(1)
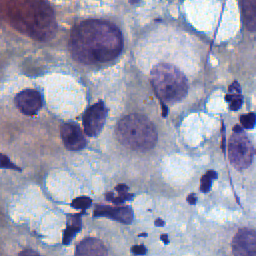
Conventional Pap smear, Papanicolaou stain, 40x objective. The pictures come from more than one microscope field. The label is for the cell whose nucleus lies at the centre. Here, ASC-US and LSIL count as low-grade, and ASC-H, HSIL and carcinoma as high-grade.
Grade: negative for intraepithelial lesion or malignancy (NILM)
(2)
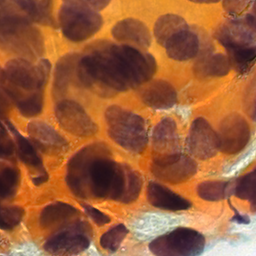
Grade: high-grade
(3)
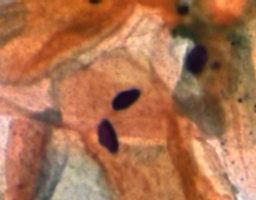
Grade: negative for intraepithelial lesion or malignancy (NILM)
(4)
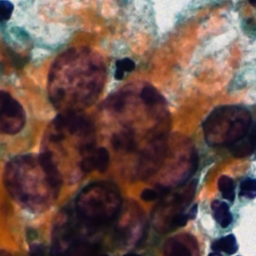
Grade: high-grade
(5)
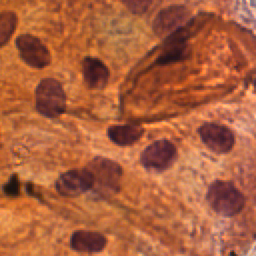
Grade: negative for intraepithelial lesion or malignancy (NILM)